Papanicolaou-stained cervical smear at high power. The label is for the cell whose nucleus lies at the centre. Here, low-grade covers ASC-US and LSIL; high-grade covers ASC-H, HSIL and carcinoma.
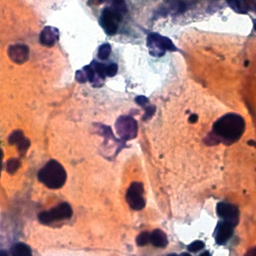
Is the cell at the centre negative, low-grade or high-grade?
Read as negative for intraepithelial lesion or malignancy (NILM).